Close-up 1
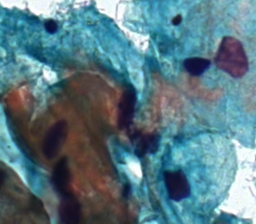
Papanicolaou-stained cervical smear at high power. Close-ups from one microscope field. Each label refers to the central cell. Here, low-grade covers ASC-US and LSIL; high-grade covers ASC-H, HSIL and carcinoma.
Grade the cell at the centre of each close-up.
Read as NILM.
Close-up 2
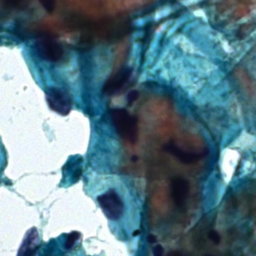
Seen here: NILM.